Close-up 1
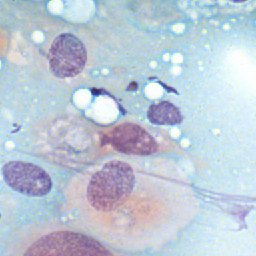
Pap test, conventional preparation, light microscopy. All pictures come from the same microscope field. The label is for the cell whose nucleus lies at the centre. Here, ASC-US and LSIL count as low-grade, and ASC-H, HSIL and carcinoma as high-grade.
Negative (NILM).
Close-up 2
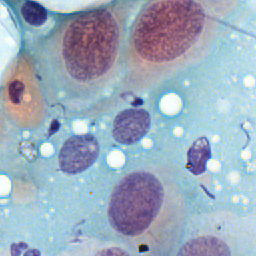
Read as negative (NILM).
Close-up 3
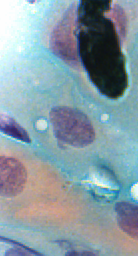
Seen here: negative (NILM).